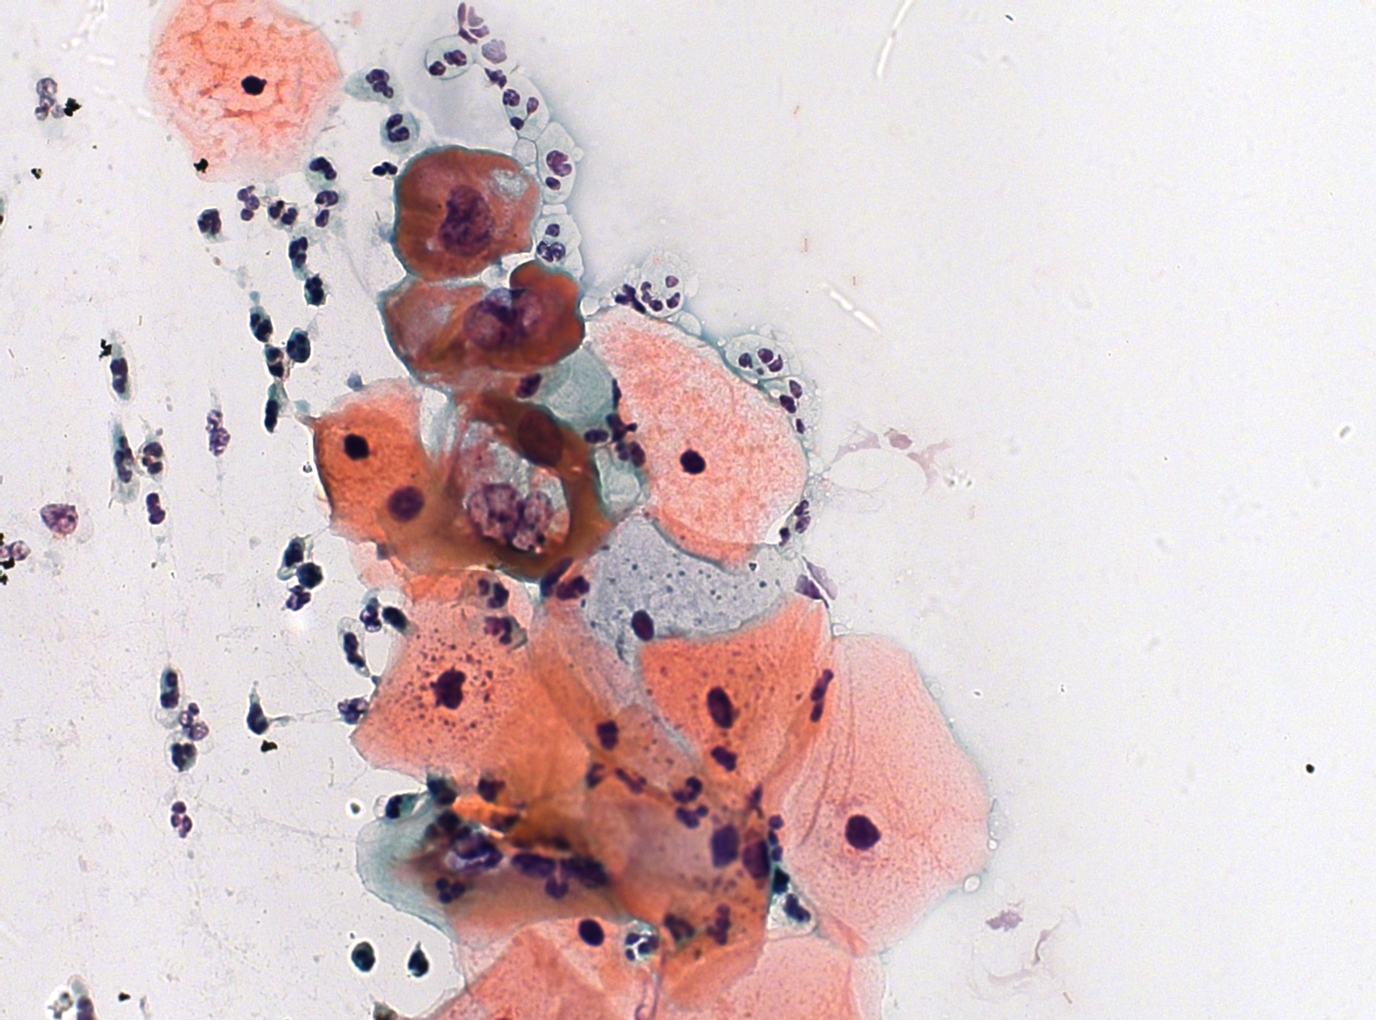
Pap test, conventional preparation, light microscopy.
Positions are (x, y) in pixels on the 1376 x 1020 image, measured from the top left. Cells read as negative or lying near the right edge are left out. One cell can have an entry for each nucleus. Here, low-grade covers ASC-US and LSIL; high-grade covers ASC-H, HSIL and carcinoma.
1. Low-grade: (467, 221)
2. Low-grade: (532, 311)
3. Low-grade: (497, 324)
4. Low-grade: (542, 435)
5. Low-grade: (497, 505)
6. Low-grade: (535, 522)
Most severe finding listed: atypical or low-grade squamous change (ASC-US or LSIL).